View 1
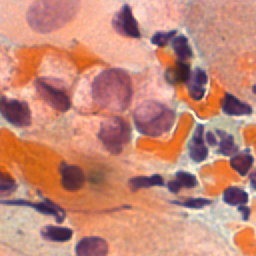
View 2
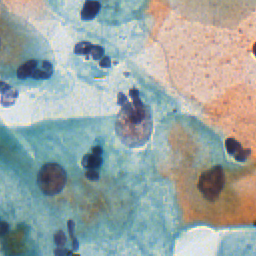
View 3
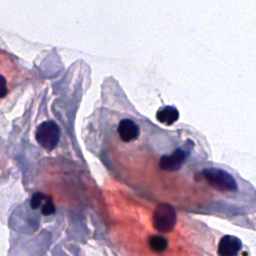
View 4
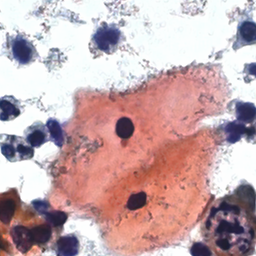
Pap test, conventional preparation, light microscopy.
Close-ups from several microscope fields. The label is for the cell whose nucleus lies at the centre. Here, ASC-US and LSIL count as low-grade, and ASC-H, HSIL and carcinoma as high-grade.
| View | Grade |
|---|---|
| 1 | NILM |
| 2 | NILM |
| 3 | NILM |
| 4 | NILM |